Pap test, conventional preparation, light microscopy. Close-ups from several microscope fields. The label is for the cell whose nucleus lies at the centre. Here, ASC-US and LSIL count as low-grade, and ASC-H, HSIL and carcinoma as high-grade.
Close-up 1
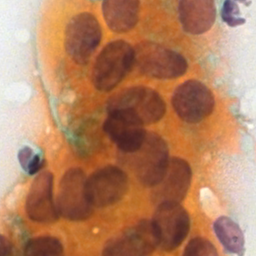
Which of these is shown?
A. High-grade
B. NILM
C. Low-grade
A. High-grade
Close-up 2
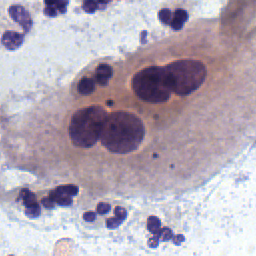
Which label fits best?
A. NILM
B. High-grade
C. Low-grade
C. Low-grade